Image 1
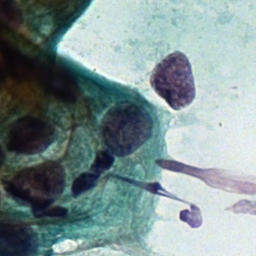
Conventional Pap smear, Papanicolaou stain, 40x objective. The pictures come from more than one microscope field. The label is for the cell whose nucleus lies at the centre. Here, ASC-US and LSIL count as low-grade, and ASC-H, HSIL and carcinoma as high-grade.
Grade: low-grade range, ASC-US to LSIL
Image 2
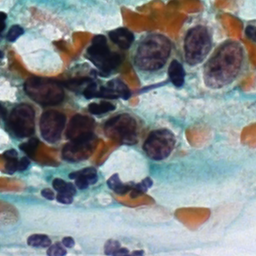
Grade: high-grade
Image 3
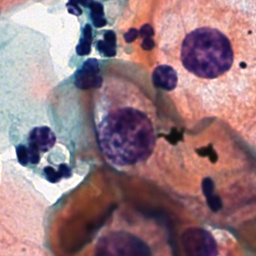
Grade: low-grade range, ASC-US to LSIL
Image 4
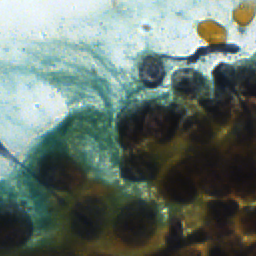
Grade: high-grade
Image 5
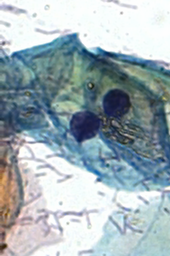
Grade: negative for intraepithelial lesion or malignancy (NILM)